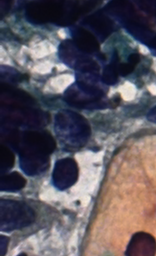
Conventional Pap smear, Papanicolaou stain, 40x objective.
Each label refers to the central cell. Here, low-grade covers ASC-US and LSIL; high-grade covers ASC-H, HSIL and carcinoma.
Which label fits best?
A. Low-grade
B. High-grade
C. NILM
B. High-grade